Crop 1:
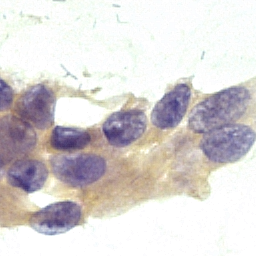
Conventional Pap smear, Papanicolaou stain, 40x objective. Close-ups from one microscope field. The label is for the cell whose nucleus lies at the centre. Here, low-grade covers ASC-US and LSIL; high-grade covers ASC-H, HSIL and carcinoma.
Classified as negative (NILM).
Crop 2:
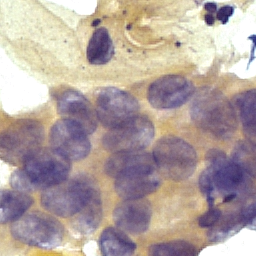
Read as negative (NILM).
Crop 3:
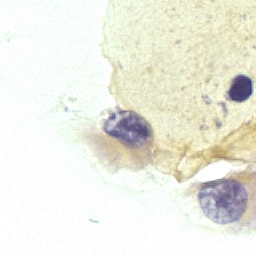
Seen here: negative (NILM).
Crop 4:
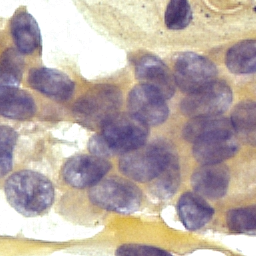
Negative (NILM).
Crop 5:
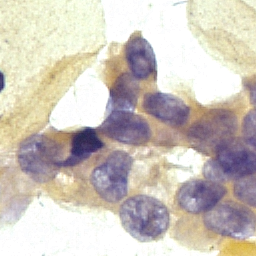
Seen here: negative (NILM).